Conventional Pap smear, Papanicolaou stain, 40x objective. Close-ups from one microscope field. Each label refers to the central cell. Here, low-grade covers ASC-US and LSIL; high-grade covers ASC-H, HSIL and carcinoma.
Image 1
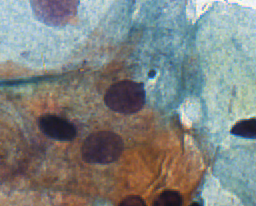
Classified as negative for intraepithelial lesion or malignancy (NILM).
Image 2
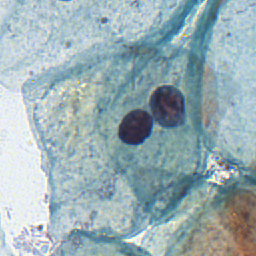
Negative for intraepithelial lesion or malignancy (NILM).
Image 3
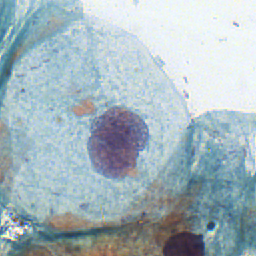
Interpretation: low-grade (ASC-US or LSIL).
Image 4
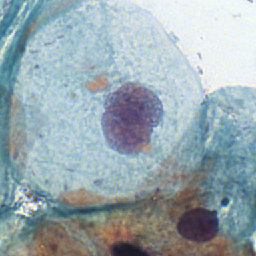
Low-grade (ASC-US or LSIL).
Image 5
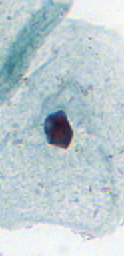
Interpretation: negative for intraepithelial lesion or malignancy (NILM).
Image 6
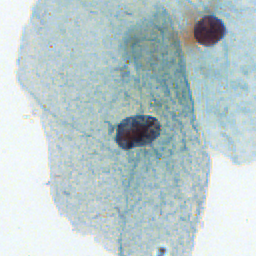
Read as negative for intraepithelial lesion or malignancy (NILM).
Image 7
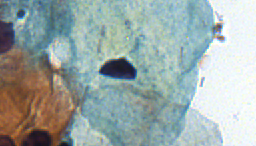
Seen here: negative for intraepithelial lesion or malignancy (NILM).